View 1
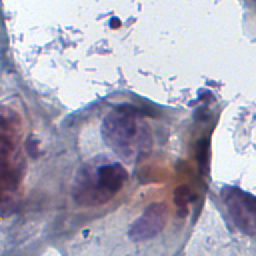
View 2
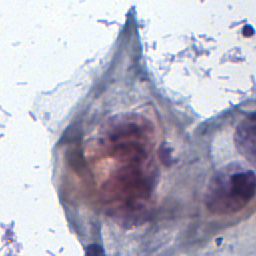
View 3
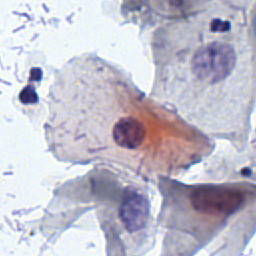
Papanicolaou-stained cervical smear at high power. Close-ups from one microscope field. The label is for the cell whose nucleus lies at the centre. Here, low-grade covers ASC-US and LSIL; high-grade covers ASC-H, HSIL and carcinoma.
{"view_1": "low-grade", "view_2": "low-grade", "view_3": "NILM"}